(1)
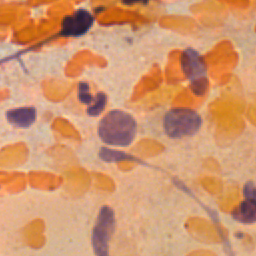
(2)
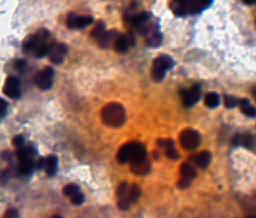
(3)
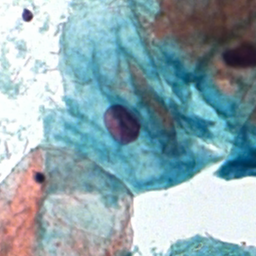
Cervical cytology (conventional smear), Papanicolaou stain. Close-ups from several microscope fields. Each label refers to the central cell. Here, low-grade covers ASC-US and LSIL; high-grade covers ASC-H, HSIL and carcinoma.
Image 1: NILM
Image 2: NILM
Image 3: NILM